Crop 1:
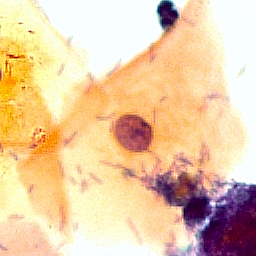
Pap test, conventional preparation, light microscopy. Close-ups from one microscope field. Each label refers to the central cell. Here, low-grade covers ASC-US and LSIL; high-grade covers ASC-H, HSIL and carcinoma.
{"grade": "NILM"}
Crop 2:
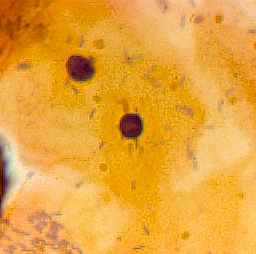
{"grade": "NILM"}
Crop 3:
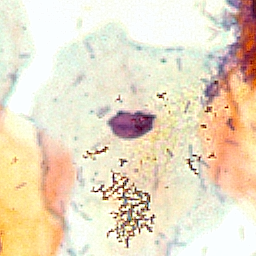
{"grade": "NILM"}
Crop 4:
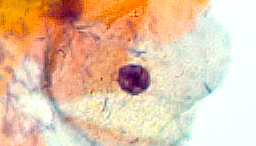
{"grade": "NILM"}